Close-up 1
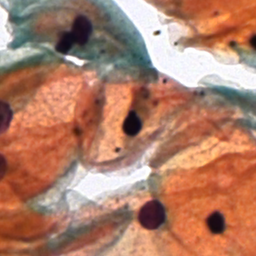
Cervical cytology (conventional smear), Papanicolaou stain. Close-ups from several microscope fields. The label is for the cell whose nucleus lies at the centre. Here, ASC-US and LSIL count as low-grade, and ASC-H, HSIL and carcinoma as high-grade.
Classified as negative for intraepithelial lesion or malignancy (NILM).
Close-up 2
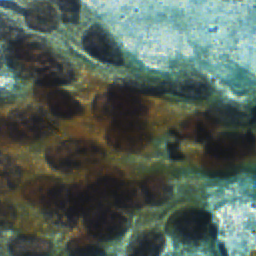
Read as high-grade.
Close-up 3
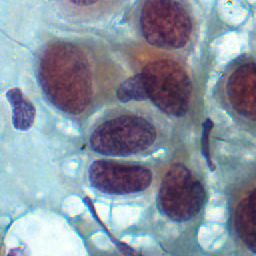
Classified as high-grade.
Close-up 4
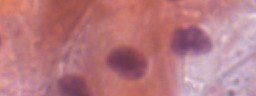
Negative for intraepithelial lesion or malignancy (NILM).
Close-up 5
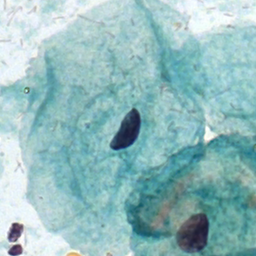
Seen here: negative for intraepithelial lesion or malignancy (NILM).
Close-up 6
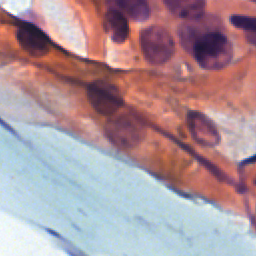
Negative for intraepithelial lesion or malignancy (NILM).